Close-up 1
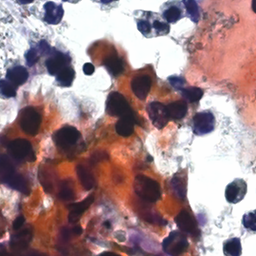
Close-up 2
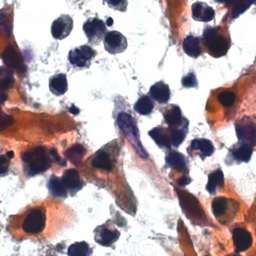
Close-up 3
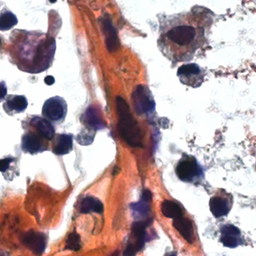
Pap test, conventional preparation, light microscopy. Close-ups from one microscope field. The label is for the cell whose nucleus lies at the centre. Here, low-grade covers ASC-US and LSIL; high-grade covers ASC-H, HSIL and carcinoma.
Close-up 1: high-grade range, ASC-H to squamous cell carcinoma
Close-up 2: high-grade range, ASC-H to squamous cell carcinoma
Close-up 3: high-grade range, ASC-H to squamous cell carcinoma